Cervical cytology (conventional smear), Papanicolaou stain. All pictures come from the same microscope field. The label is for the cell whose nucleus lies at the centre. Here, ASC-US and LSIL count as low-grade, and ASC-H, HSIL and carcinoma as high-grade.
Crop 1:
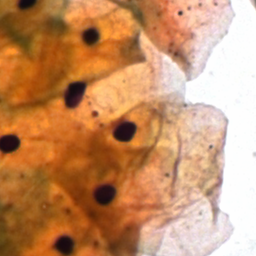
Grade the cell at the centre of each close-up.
Interpretation: negative for intraepithelial lesion or malignancy (NILM).
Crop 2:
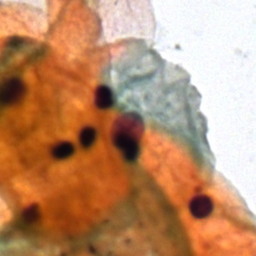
Negative for intraepithelial lesion or malignancy (NILM).
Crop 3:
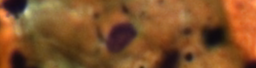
Negative for intraepithelial lesion or malignancy (NILM).
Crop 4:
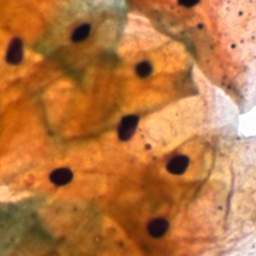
Classified as negative for intraepithelial lesion or malignancy (NILM).
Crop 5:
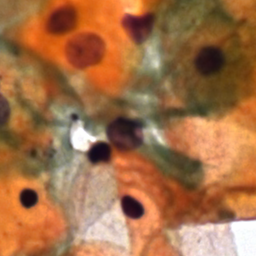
Negative for intraepithelial lesion or malignancy (NILM).
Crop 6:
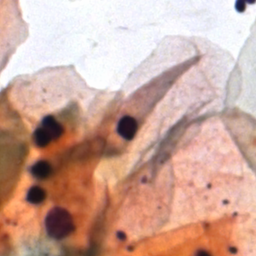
Negative for intraepithelial lesion or malignancy (NILM).